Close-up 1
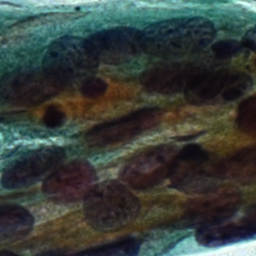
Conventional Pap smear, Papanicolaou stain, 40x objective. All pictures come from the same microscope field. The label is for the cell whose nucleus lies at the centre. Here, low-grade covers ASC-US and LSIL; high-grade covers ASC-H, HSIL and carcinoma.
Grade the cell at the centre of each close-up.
Interpretation: high-grade (ASC-H or worse).
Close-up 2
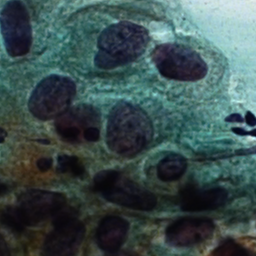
Read as high-grade (ASC-H or worse).